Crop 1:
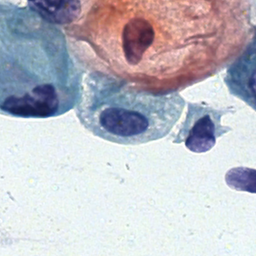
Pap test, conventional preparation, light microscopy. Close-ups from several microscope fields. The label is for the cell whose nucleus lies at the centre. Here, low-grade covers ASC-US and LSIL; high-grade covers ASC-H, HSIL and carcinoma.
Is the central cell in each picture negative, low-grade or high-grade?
NILM.
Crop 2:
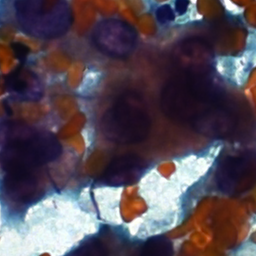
High-grade (ASC-H or worse).
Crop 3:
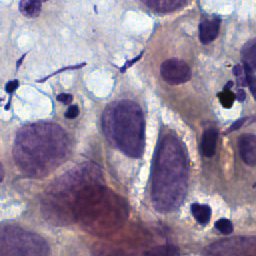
High-grade (ASC-H or worse).
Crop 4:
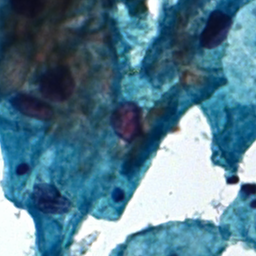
Classified as NILM.